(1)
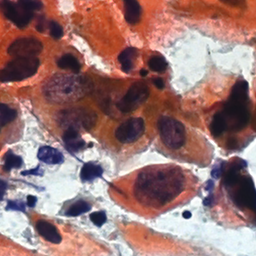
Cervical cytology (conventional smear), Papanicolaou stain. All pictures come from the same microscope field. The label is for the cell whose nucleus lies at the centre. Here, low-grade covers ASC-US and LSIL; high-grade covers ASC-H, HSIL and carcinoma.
{"grade": "high-grade"}
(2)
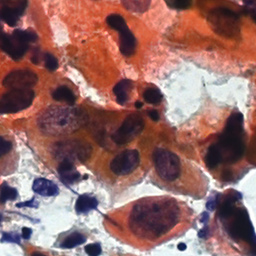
{"grade": "high-grade"}
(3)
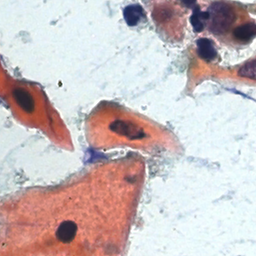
{"grade": "low-grade"}
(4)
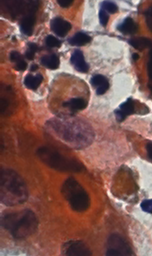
{"grade": "low-grade"}
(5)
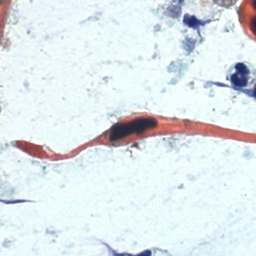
{"grade": "high-grade"}
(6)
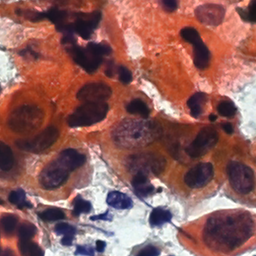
{"grade": "high-grade"}
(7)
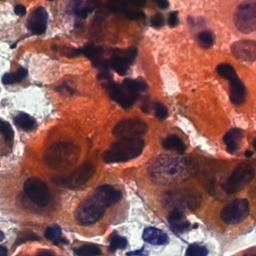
{"grade": "high-grade"}
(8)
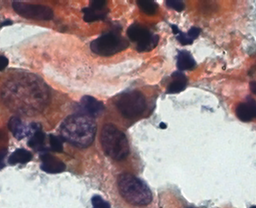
{"grade": "high-grade"}